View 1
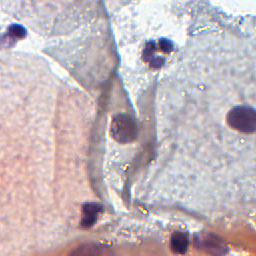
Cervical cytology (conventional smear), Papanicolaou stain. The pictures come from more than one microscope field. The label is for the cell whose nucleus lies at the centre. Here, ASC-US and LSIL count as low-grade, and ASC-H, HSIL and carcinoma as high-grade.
{"grade": "NILM"}
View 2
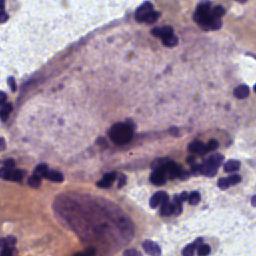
{"grade": "NILM"}
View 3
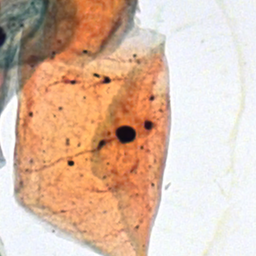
{"grade": "NILM"}
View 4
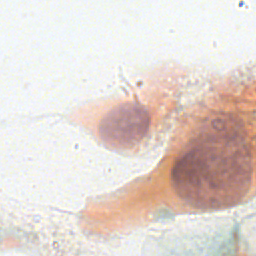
{"grade": "NILM"}
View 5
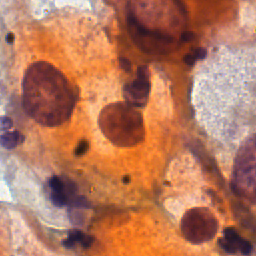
{"grade": "low-grade"}